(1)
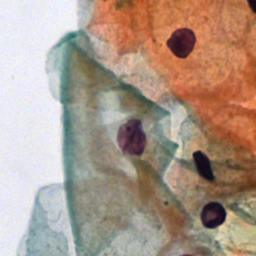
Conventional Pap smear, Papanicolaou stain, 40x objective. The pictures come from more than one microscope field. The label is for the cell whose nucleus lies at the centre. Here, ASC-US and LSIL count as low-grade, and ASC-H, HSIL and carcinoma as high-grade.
Grade: negative for intraepithelial lesion or malignancy (NILM)
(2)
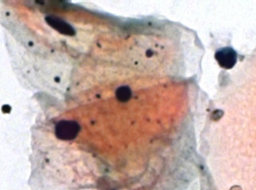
Grade: negative for intraepithelial lesion or malignancy (NILM)
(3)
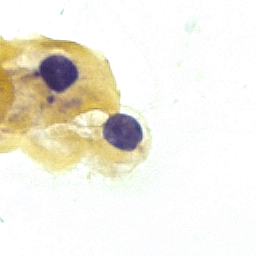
Grade: atypical or low-grade squamous change (ASC-US or LSIL)